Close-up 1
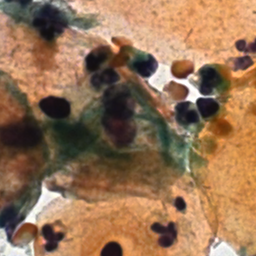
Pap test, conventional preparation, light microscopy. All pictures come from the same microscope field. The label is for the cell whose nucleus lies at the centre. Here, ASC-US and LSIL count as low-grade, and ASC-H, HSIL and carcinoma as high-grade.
{"grade": "NILM"}
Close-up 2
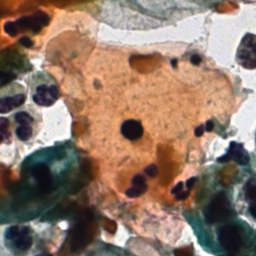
{"grade": "NILM"}
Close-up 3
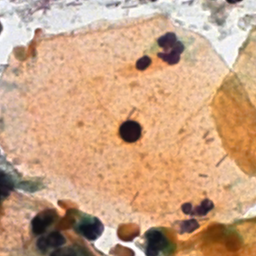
{"grade": "NILM"}
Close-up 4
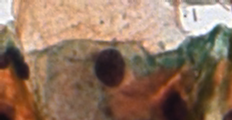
{"grade": "NILM"}
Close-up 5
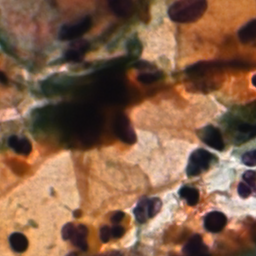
{"grade": "NILM"}